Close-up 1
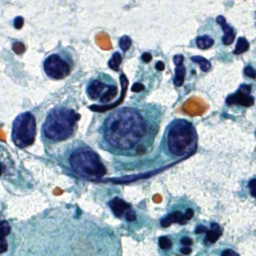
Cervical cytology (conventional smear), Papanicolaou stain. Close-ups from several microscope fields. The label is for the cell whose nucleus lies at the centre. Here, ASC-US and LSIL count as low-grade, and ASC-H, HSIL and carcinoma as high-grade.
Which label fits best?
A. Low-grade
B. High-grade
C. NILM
B. High-grade
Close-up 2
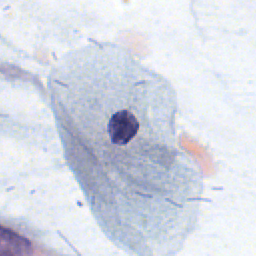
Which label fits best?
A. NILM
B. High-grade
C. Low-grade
A. NILM
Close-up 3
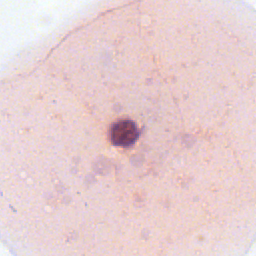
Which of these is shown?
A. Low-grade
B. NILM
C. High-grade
B. NILM